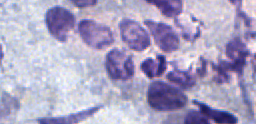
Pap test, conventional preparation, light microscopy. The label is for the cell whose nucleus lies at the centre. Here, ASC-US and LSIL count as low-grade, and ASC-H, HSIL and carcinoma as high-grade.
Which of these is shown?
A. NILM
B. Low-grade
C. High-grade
A. NILM